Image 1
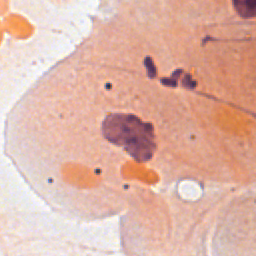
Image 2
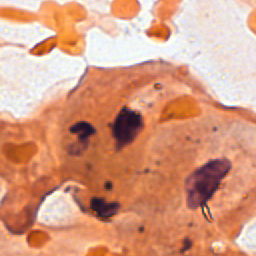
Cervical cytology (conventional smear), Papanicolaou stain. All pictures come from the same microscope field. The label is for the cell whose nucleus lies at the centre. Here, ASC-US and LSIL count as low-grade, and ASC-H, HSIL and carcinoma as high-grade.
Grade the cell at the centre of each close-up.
Image 1: atypical or low-grade squamous change (ASC-US or LSIL)
Image 2: atypical or low-grade squamous change (ASC-US or LSIL)